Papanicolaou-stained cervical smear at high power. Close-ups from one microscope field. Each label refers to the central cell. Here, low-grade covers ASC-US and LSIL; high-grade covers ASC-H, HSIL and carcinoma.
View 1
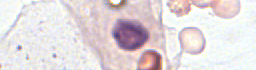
Interpretation: negative for intraepithelial lesion or malignancy (NILM).
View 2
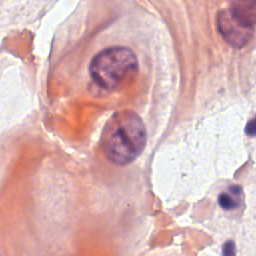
Read as atypical or low-grade squamous change (ASC-US or LSIL).
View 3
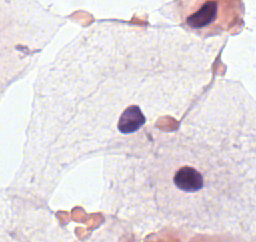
Interpretation: negative for intraepithelial lesion or malignancy (NILM).
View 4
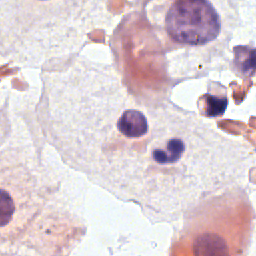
Interpretation: negative for intraepithelial lesion or malignancy (NILM).